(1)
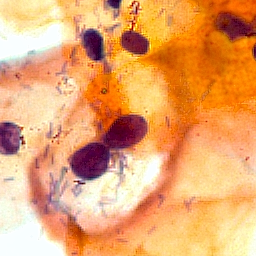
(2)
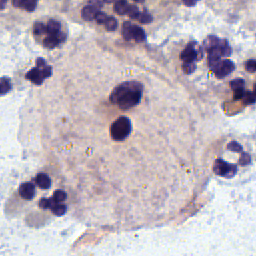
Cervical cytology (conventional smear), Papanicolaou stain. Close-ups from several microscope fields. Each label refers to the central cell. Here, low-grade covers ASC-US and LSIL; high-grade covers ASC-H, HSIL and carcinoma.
Image 1: atypical or low-grade squamous change (ASC-US or LSIL)
Image 2: negative (NILM)